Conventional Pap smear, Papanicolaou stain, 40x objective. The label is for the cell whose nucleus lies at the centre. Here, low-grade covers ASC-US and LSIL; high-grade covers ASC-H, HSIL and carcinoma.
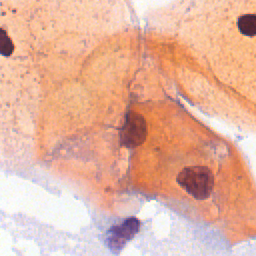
Interpretation: negative for intraepithelial lesion or malignancy (NILM).